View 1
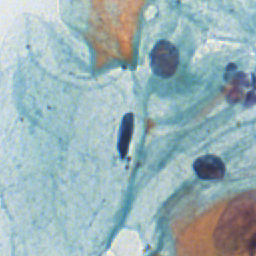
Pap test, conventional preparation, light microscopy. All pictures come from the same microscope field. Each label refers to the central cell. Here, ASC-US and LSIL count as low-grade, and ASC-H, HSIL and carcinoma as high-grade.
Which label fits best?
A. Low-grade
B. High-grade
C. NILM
C. NILM
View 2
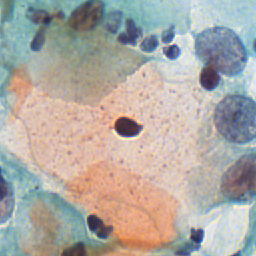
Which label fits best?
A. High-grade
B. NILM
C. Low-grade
B. NILM